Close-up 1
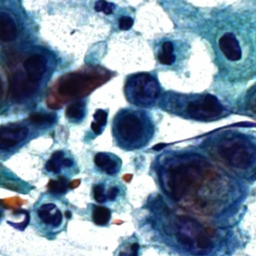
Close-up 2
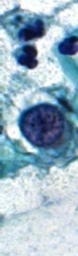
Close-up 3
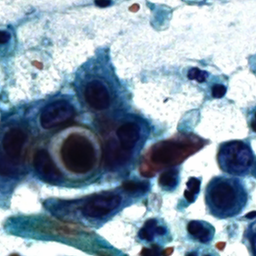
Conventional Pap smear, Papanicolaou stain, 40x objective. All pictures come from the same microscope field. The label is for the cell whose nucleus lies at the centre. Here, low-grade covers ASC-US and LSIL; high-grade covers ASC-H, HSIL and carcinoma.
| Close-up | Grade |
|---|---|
| 1 | high-grade |
| 2 | high-grade |
| 3 | high-grade |